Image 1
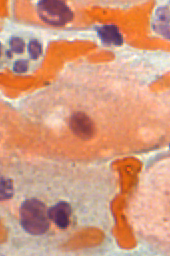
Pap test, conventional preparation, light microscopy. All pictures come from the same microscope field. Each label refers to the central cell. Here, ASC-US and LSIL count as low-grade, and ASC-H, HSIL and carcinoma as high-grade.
Read as NILM.
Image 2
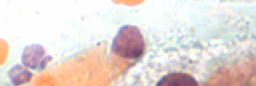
Classified as NILM.
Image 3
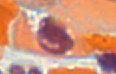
Seen here: NILM.
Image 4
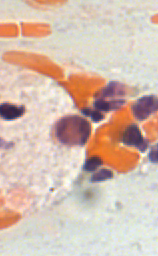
Seen here: NILM.